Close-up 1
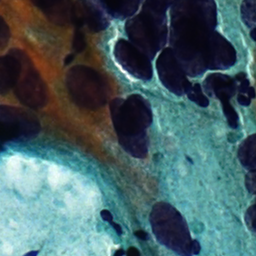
Papanicolaou-stained cervical smear at high power.
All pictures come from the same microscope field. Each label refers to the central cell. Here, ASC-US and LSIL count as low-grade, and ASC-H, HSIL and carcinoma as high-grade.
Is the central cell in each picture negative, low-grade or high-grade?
Classified as high-grade.
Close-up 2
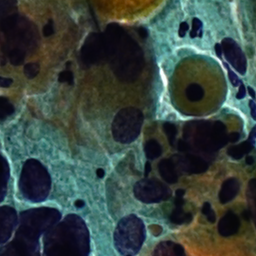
High-grade.
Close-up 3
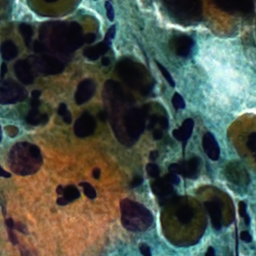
Classified as high-grade.
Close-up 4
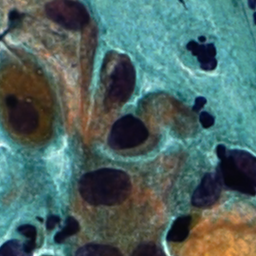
Classified as high-grade.